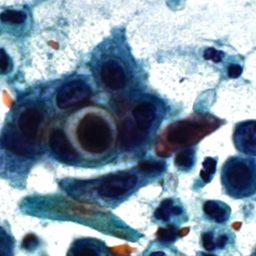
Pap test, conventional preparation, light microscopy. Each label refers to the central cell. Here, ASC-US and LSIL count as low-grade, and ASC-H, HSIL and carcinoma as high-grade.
{"grade": "high-grade"}